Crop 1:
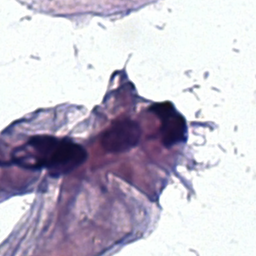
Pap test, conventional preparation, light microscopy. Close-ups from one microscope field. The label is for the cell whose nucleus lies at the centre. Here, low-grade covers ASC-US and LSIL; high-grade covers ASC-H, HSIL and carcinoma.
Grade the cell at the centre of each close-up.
Classified as negative (NILM).
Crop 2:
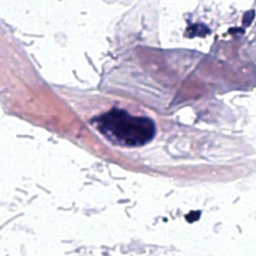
Classified as low-grade range, ASC-US to LSIL.
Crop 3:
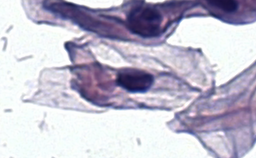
Seen here: negative (NILM).
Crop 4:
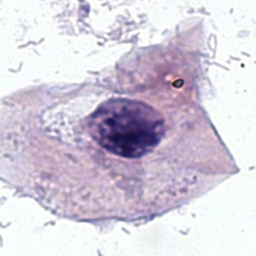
Interpretation: low-grade range, ASC-US to LSIL.
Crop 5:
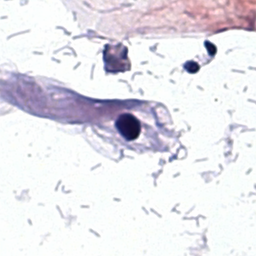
Interpretation: negative (NILM).